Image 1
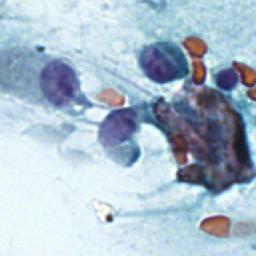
Papanicolaou-stained cervical smear at high power.
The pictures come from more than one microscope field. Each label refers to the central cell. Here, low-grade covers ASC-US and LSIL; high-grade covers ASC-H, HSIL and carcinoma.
Negative (NILM).
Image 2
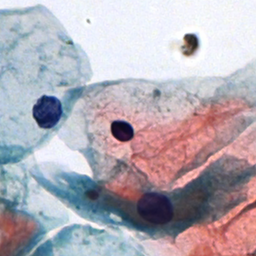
Classified as negative (NILM).